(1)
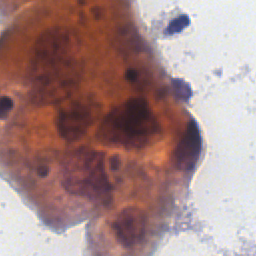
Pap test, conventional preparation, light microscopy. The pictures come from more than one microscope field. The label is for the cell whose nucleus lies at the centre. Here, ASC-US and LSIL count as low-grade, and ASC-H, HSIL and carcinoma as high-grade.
Grade: low-grade (ASC-US or LSIL)
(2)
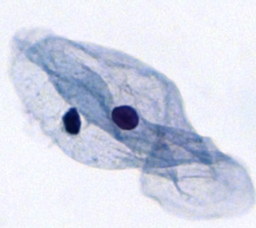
Grade: negative for intraepithelial lesion or malignancy (NILM)
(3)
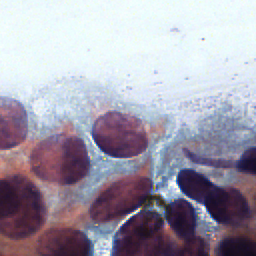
Grade: high-grade squamous abnormality (ASC-H, HSIL or carcinoma)